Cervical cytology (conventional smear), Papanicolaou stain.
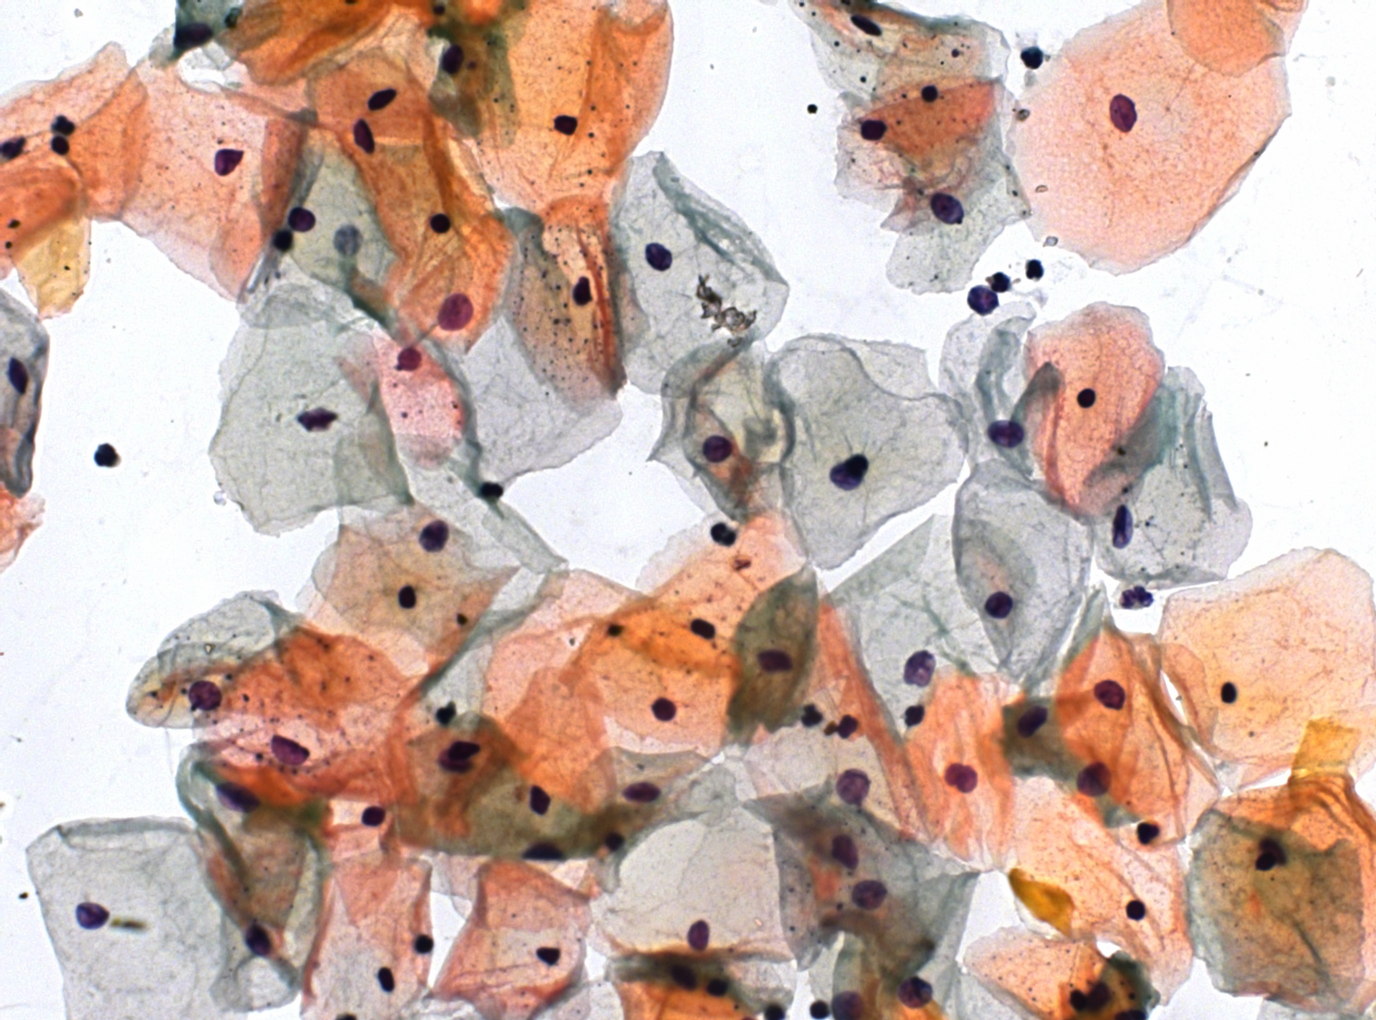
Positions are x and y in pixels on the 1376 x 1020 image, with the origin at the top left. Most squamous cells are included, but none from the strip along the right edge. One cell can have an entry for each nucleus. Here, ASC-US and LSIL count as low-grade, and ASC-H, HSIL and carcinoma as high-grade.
1. NILM: x=868, y=26
2. NILM: x=195, y=31
3. NILM: x=456, y=60
4. NILM: x=934, y=95
5. NILM: x=384, y=100
6. NILM: x=1129, y=109
7. NILM: x=563, y=122
8. NILM: x=874, y=132
9. NILM: x=364, y=137
10. NILM: x=59, y=145
11. NILM: x=230, y=156
12. NILM: x=948, y=209
13. NILM: x=304, y=217
14. NILM: x=445, y=221
15. NILM: x=358, y=243
16. NILM: x=662, y=253
17. NILM: x=583, y=292
18. NILM: x=456, y=311
19. NILM: x=408, y=357
20. NILM: x=20, y=371
21. NILM: x=1087, y=397
22. NILM: x=318, y=416
23. NILM: x=1006, y=431
24. NILM: x=722, y=448
25. NILM: x=848, y=472
26. NILM: x=1120, y=523
27. NILM: x=433, y=536
28. NILM: x=407, y=601
29. NILM: x=1001, y=602
30. NILM: x=704, y=624
31. NILM: x=776, y=659
32. NILM: x=922, y=662
33. NILM: x=1233, y=692
34. NILM: x=1115, y=693
35. NILM: x=207, y=694
36. NILM: x=664, y=708
37. NILM: x=1029, y=715
38. NILM: x=460, y=749
39. NILM: x=290, y=751
40. NILM: x=458, y=761
41. NILM: x=1104, y=775
42. NILM: x=966, y=777
43. NILM: x=854, y=786
44. NILM: x=647, y=792
45. NILM: x=542, y=796
46. NILM: x=237, y=797
47. NILM: x=372, y=815
48. NILM: x=850, y=843
49. NILM: x=549, y=851
50. NILM: x=1265, y=862
51. NILM: x=873, y=895
52. NILM: x=1136, y=907
53. NILM: x=94, y=917
54. NILM: x=706, y=928
55. NILM: x=262, y=939
56. NILM: x=544, y=952
57. NILM: x=682, y=977
58. NILM: x=391, y=982
59. NILM: x=920, y=988
60. NILM: x=724, y=990
61. NILM: x=844, y=1004
Listed nuclei by grade: 61 NILM.
Most severe finding listed: NILM.